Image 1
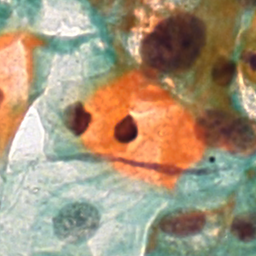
Pap test, conventional preparation, light microscopy.
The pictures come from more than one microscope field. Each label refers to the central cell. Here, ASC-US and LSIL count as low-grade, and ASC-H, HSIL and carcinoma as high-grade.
Grade: negative (NILM)
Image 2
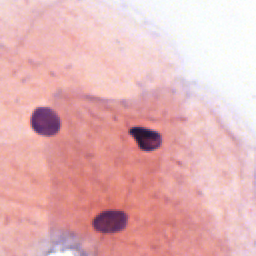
Grade: negative (NILM)